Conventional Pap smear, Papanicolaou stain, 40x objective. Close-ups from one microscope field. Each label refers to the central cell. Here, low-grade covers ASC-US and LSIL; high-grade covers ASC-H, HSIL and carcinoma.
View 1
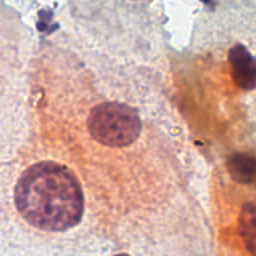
Seen here: negative (NILM).
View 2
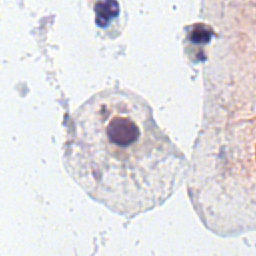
Interpretation: negative (NILM).
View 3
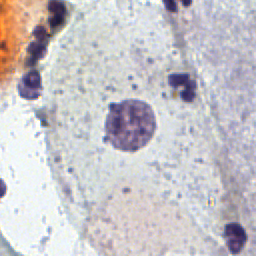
Classified as negative (NILM).
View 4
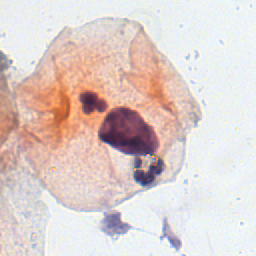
Interpretation: low-grade.
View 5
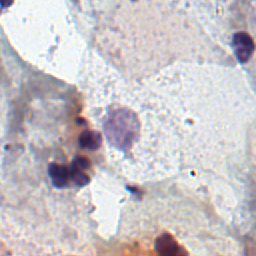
Negative (NILM).